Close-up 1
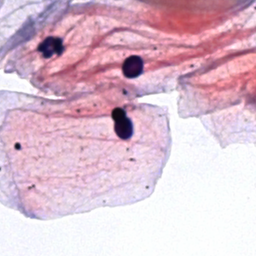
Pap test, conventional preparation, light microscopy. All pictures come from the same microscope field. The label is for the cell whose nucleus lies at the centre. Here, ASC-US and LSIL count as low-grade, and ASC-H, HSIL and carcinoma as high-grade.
Interpretation: negative (NILM).
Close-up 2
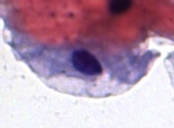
Interpretation: negative (NILM).
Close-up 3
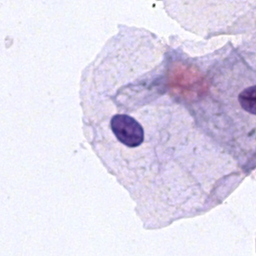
Interpretation: negative (NILM).
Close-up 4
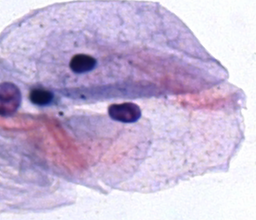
Seen here: negative (NILM).
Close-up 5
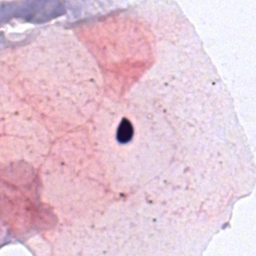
Read as negative (NILM).
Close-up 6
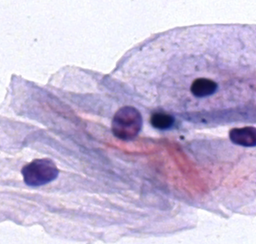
Seen here: negative (NILM).